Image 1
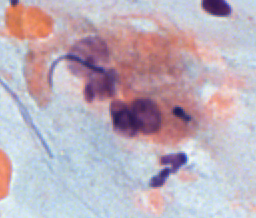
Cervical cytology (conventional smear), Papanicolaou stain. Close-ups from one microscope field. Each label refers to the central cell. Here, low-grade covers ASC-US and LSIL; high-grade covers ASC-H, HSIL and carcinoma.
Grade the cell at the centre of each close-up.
Read as negative for intraepithelial lesion or malignancy (NILM).
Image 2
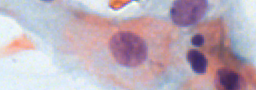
Read as negative for intraepithelial lesion or malignancy (NILM).
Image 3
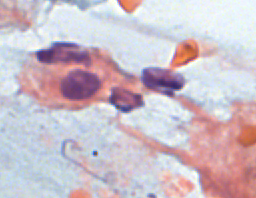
Read as negative for intraepithelial lesion or malignancy (NILM).
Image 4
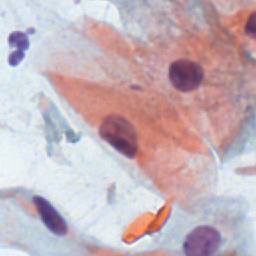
Classified as negative for intraepithelial lesion or malignancy (NILM).